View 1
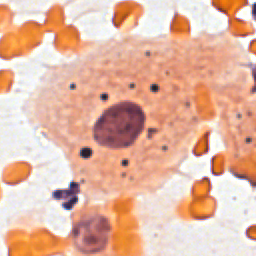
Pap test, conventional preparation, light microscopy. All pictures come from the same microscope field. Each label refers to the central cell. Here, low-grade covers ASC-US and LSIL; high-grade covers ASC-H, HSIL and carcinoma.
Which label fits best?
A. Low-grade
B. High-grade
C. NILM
A. Low-grade
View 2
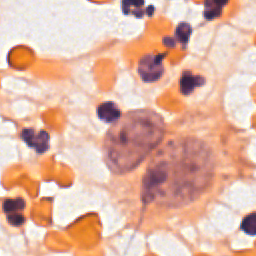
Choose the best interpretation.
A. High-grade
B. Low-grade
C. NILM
B. Low-grade